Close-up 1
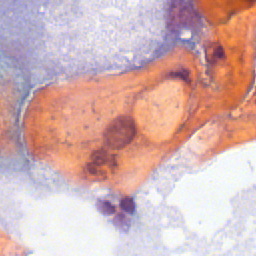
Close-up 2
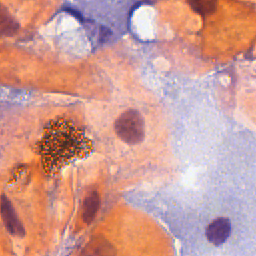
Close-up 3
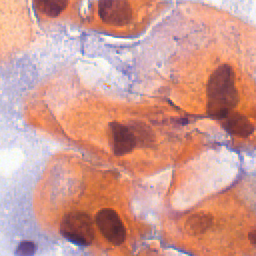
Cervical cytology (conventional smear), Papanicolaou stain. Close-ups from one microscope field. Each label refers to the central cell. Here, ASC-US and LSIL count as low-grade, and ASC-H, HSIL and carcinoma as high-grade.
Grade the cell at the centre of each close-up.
Close-up 1: negative for intraepithelial lesion or malignancy (NILM)
Close-up 2: negative for intraepithelial lesion or malignancy (NILM)
Close-up 3: negative for intraepithelial lesion or malignancy (NILM)